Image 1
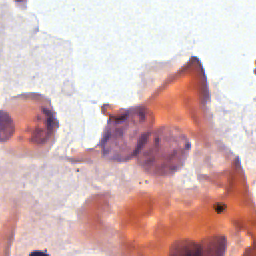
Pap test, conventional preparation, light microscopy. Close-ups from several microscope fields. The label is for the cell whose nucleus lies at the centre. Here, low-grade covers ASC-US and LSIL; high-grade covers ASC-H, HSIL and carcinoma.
Classified as low-grade.
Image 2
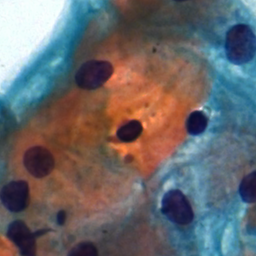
Seen here: negative for intraepithelial lesion or malignancy (NILM).
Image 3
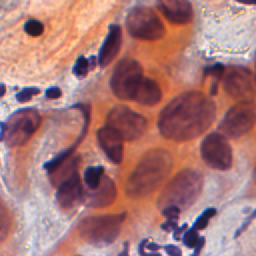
Negative for intraepithelial lesion or malignancy (NILM).